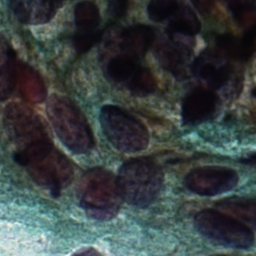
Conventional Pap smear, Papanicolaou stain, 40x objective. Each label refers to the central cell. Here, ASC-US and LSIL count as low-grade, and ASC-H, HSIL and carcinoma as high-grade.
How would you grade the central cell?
Seen here: high-grade squamous abnormality (ASC-H, HSIL or carcinoma).